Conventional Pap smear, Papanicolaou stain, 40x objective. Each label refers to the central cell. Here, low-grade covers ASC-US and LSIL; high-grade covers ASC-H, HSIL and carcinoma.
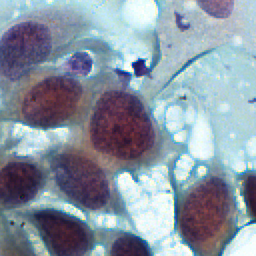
Grade: high-grade range, ASC-H to squamous cell carcinoma